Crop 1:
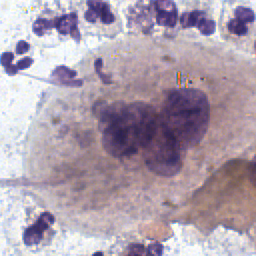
Pap test, conventional preparation, light microscopy.
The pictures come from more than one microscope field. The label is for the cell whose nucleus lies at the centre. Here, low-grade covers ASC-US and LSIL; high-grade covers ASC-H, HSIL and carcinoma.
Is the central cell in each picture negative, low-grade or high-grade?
Interpretation: low-grade (ASC-US or LSIL).
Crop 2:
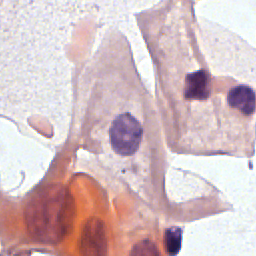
Classified as NILM.
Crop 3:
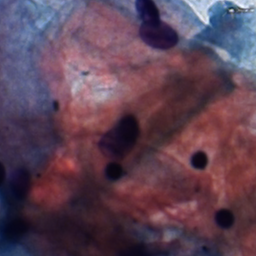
Interpretation: NILM.
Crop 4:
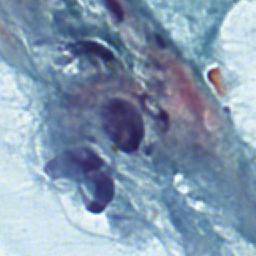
Classified as low-grade (ASC-US or LSIL).
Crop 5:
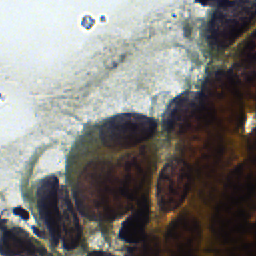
Classified as high-grade squamous abnormality (ASC-H, HSIL or carcinoma).